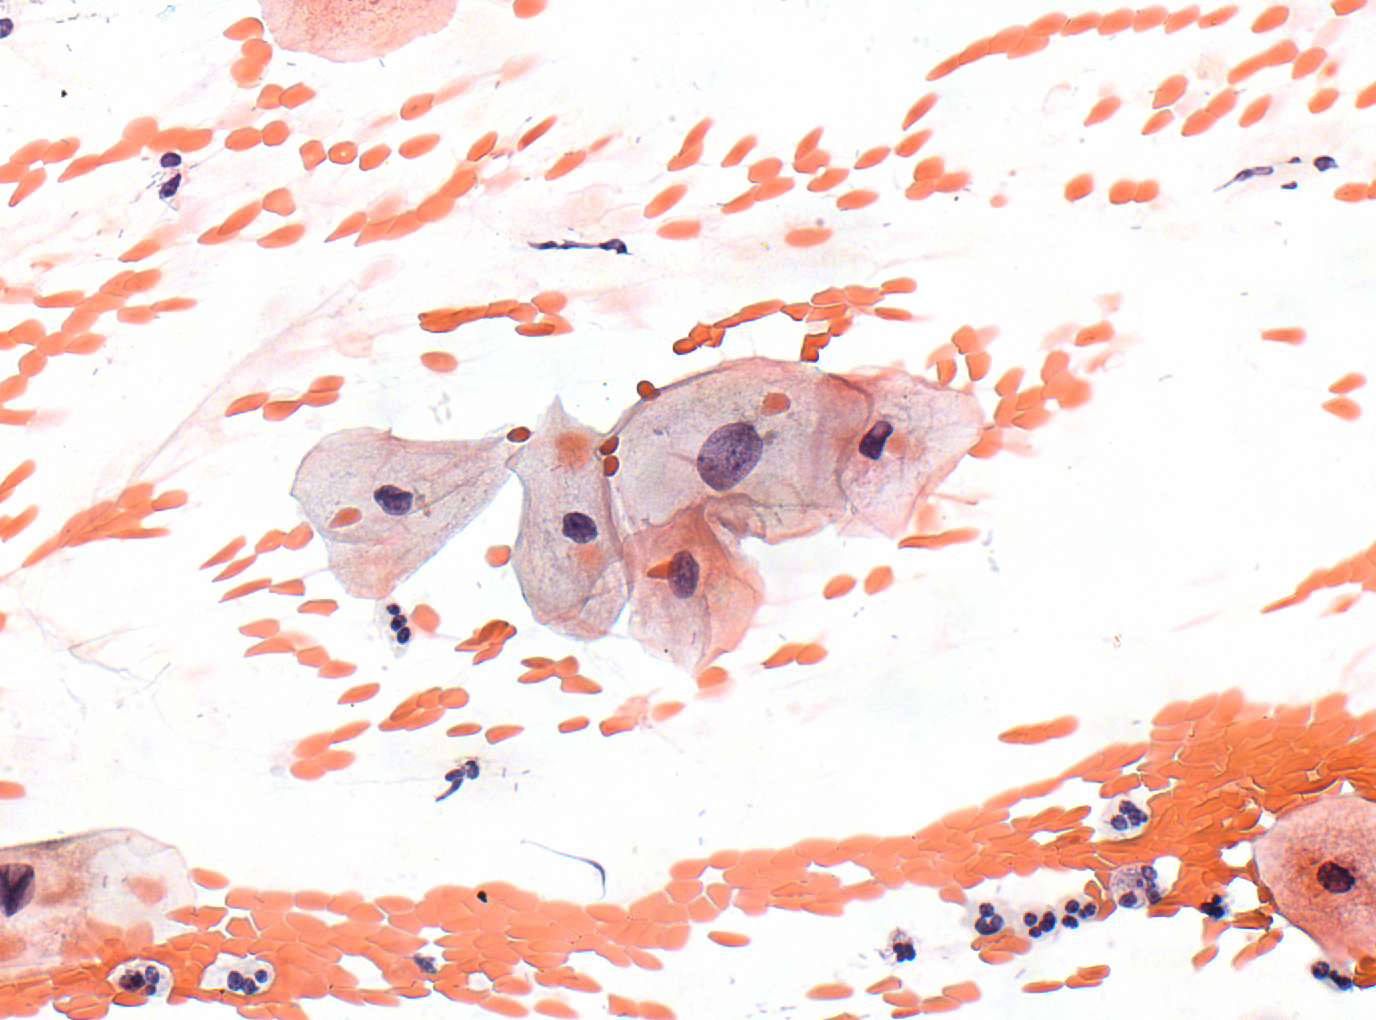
Papanicolaou-stained cervical smear at high power.
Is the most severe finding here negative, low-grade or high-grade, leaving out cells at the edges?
Low-grade range, ASC-US to LSIL.
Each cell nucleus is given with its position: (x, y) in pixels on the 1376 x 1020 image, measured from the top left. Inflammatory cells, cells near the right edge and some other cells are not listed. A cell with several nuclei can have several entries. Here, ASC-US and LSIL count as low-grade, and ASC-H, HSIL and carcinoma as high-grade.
1. NILM: (880, 434)
2. Low-grade: (736, 456)
3. NILM: (396, 496)
4. NILM: (572, 524)
5. NILM: (690, 572)
6. NILM: (12, 891)